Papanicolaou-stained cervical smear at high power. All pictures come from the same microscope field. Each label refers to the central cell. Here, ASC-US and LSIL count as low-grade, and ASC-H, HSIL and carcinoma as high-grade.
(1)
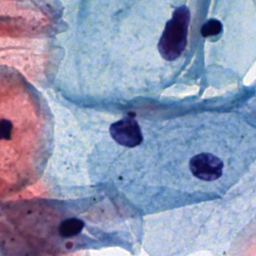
Interpretation: negative (NILM).
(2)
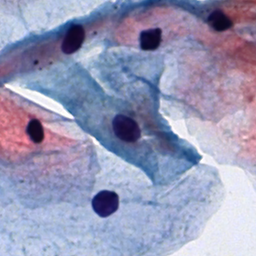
Negative (NILM).
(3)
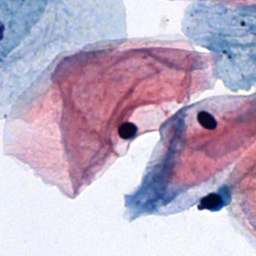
Interpretation: negative (NILM).
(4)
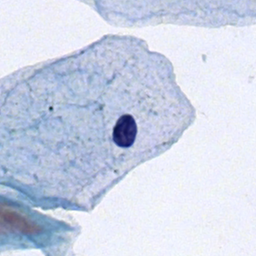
Seen here: negative (NILM).
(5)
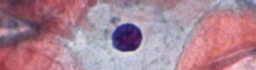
Classified as negative (NILM).